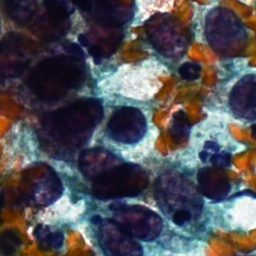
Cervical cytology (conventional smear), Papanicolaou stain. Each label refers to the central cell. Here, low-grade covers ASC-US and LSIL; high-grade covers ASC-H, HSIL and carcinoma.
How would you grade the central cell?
High-grade (ASC-H or worse).